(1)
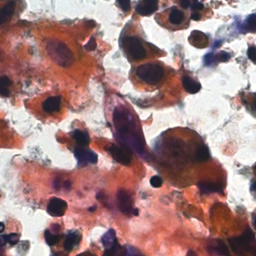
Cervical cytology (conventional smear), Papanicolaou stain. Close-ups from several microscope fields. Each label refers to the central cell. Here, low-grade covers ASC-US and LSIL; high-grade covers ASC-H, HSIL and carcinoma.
High-grade range, ASC-H to squamous cell carcinoma.
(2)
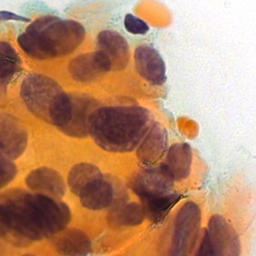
Classified as high-grade range, ASC-H to squamous cell carcinoma.
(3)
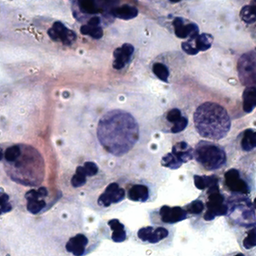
NILM.
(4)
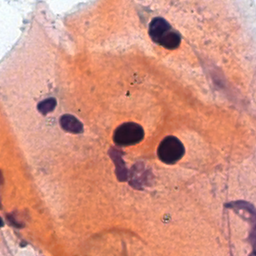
Seen here: NILM.